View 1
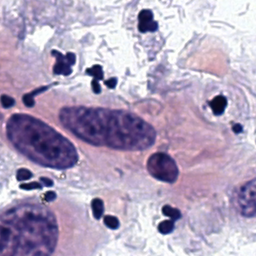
Cervical cytology (conventional smear), Papanicolaou stain.
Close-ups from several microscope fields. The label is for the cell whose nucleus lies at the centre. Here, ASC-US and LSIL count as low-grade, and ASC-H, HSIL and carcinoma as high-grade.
{"grade": "low-grade"}
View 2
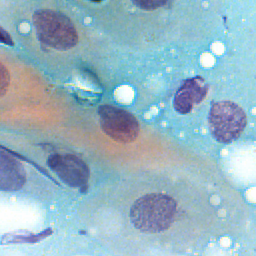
{"grade": "NILM"}
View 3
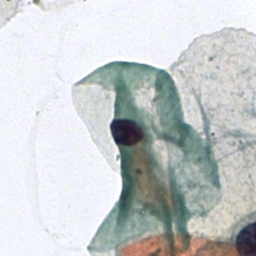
{"grade": "NILM"}
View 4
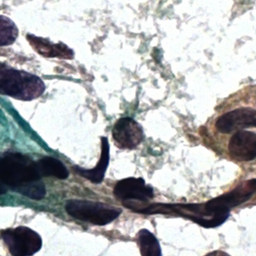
{"grade": "high-grade"}
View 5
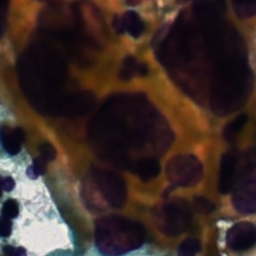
{"grade": "high-grade"}